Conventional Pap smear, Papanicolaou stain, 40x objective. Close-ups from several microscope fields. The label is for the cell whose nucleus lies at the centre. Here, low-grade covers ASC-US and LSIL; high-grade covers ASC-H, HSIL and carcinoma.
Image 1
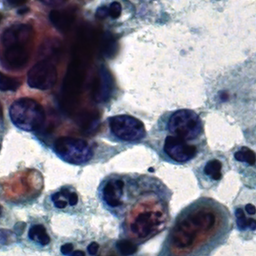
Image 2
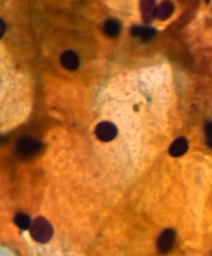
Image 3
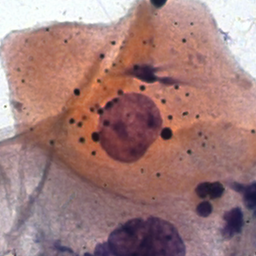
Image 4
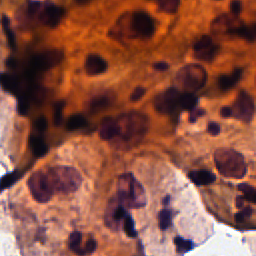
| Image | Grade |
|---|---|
| 1 | high-grade squamous abnormality (ASC-H, HSIL or carcinoma) |
| 2 | negative for intraepithelial lesion or malignancy (NILM) |
| 3 | low-grade |
| 4 | negative for intraepithelial lesion or malignancy (NILM) |